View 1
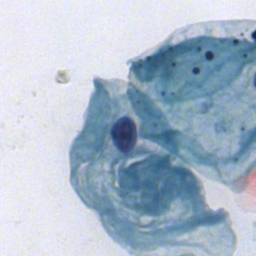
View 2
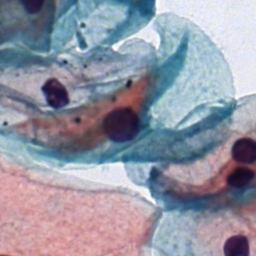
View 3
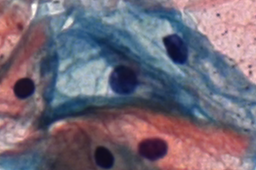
Papanicolaou-stained cervical smear at high power.
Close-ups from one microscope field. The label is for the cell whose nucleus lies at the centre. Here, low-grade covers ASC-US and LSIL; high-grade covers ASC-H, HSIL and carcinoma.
View 1: negative (NILM)
View 2: negative (NILM)
View 3: negative (NILM)